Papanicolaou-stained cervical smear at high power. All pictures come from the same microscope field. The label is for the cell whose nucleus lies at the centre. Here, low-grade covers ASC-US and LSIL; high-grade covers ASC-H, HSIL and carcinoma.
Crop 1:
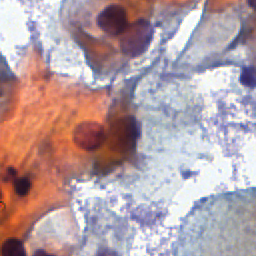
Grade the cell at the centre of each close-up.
Seen here: negative (NILM).
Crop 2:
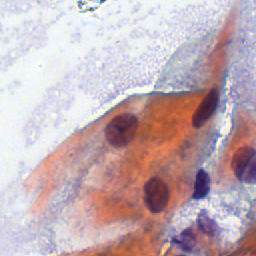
Read as negative (NILM).
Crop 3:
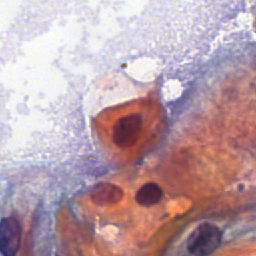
Interpretation: negative (NILM).
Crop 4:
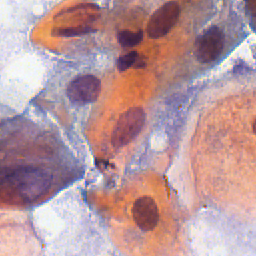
Negative (NILM).
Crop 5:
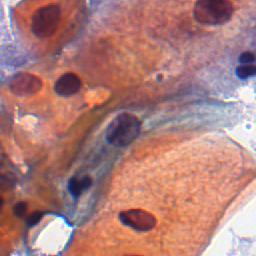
Negative (NILM).